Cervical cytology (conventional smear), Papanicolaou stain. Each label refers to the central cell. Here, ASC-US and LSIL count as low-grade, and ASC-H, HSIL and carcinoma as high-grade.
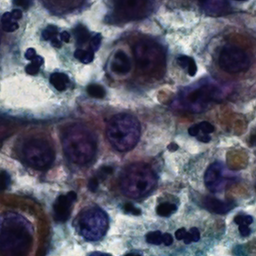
Grade: high-grade (ASC-H or worse)